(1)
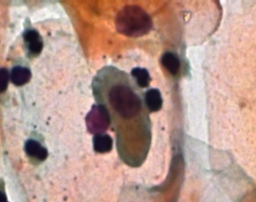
Cervical cytology (conventional smear), Papanicolaou stain.
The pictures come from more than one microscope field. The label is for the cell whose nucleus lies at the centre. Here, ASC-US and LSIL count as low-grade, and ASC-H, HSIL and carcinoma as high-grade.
{"grade": "NILM"}
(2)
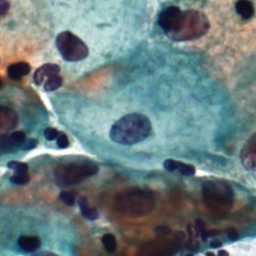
{"grade": "NILM"}
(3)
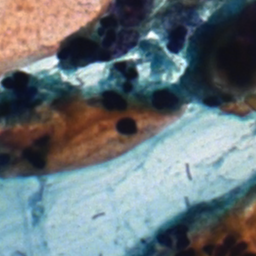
{"grade": "NILM"}
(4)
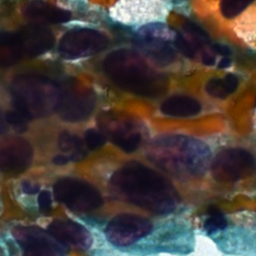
{"grade": "high-grade"}